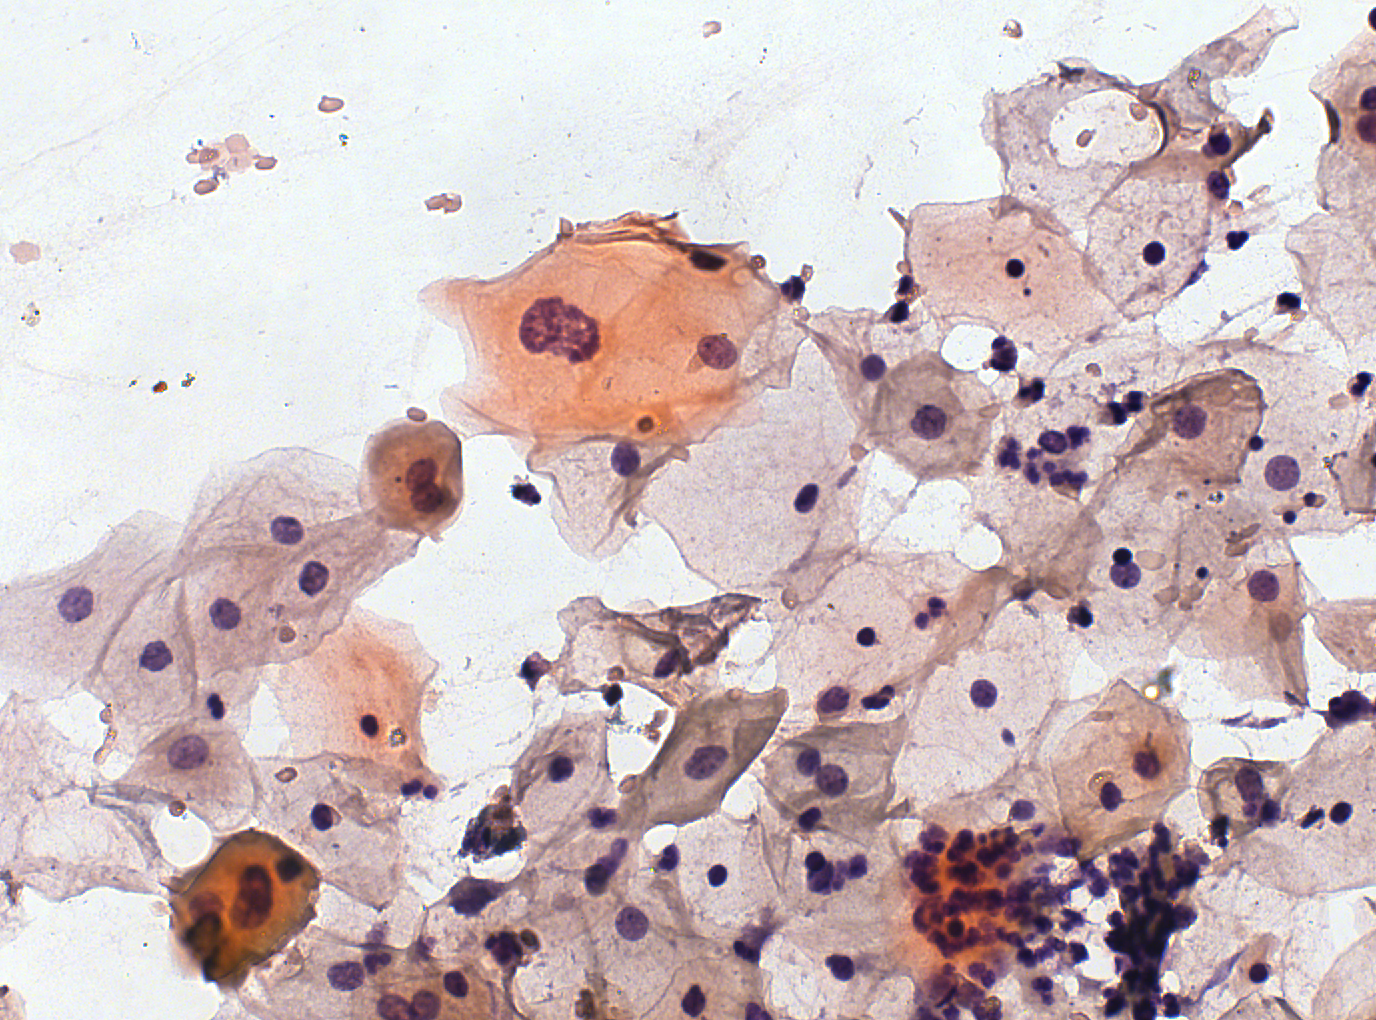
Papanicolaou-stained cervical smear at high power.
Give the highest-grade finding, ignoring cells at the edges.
Low-grade range, ASC-US to LSIL.
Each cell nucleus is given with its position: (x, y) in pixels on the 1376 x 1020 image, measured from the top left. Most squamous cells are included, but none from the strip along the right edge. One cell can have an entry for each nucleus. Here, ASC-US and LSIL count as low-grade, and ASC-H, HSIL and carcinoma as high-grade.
Low-grade (ASC-US or LSIL): (545, 327); (573, 335); (258, 883); (252, 908)
NILM: (1218, 148); (1223, 185); (1158, 253); (1010, 263); (715, 348); (879, 367); (926, 424); (1184, 427); (1052, 437); (630, 461); (428, 470); (431, 496); (800, 502); (278, 524); (320, 575); (1121, 577); (1267, 585); (218, 604); (80, 607); (873, 635); (161, 652); (669, 655); (986, 694); (371, 721); (186, 745); (704, 757); (1148, 758); (812, 761); (561, 772); (834, 779); (1248, 780); (1109, 790); (311, 812); (816, 874); (717, 875); (596, 883); (632, 926); (843, 968); (1258, 972); (351, 974); (461, 976); (691, 1000)